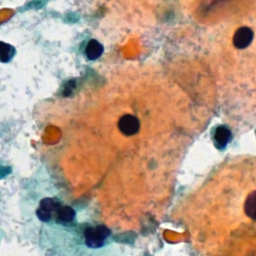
Papanicolaou-stained cervical smear at high power.
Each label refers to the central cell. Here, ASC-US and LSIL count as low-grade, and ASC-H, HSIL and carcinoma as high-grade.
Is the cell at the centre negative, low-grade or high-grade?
Classified as NILM.